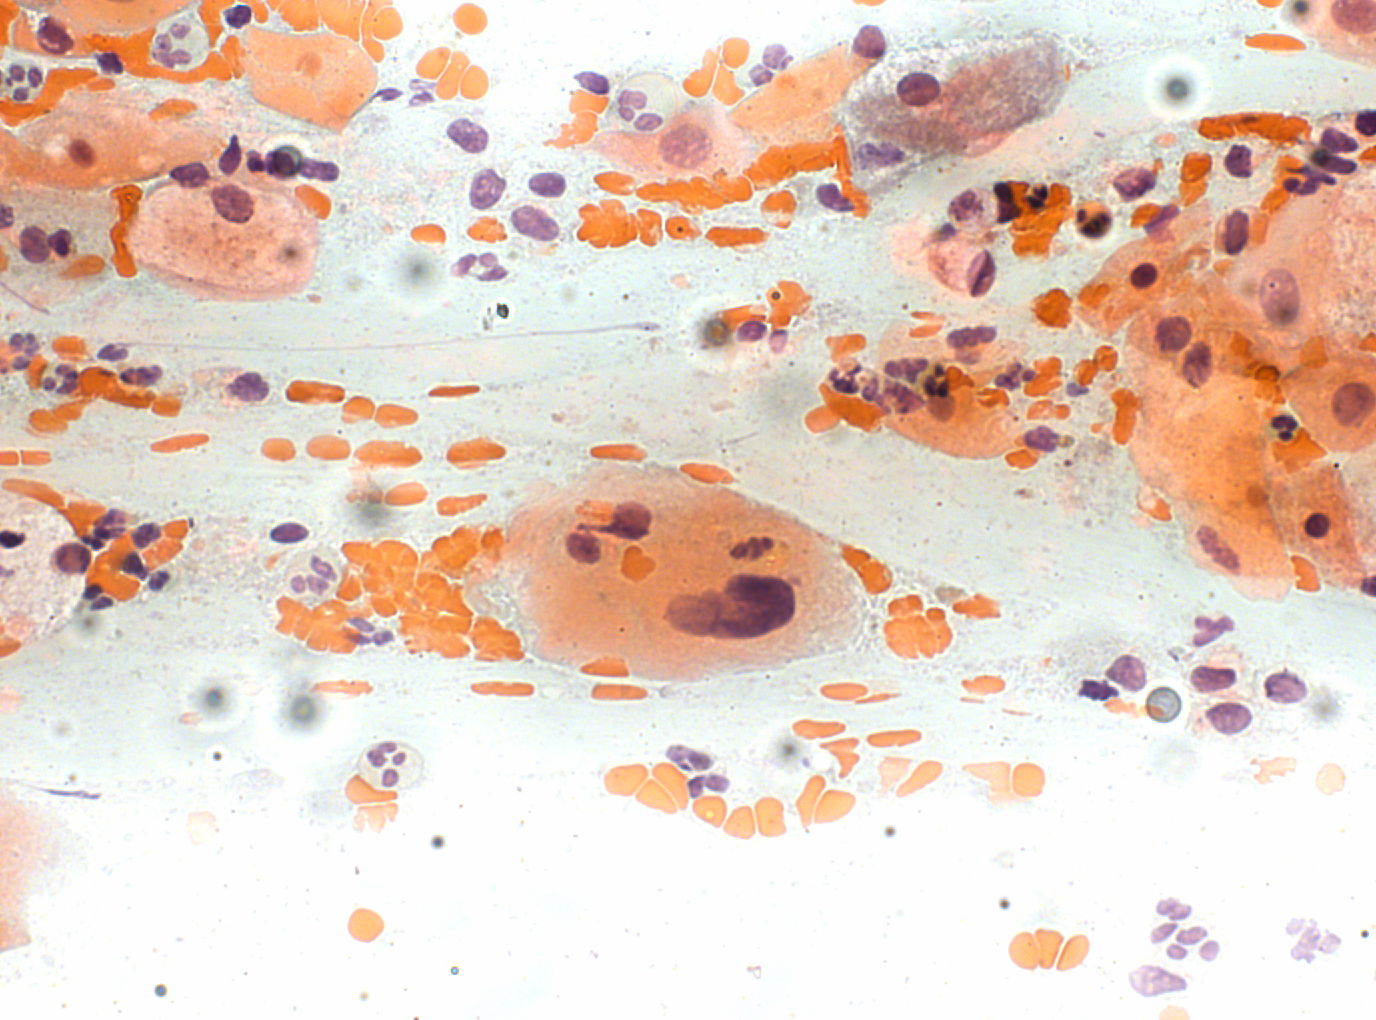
Cervical cytology (conventional smear), Papanicolaou stain.
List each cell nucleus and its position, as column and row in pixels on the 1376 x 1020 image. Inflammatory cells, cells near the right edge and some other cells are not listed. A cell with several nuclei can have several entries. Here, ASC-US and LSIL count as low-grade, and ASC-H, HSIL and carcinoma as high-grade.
Low-grade: column 752, row 609; column 688, row 616
NILM: column 58, row 37; column 869, row 43; column 920, row 83; column 688, row 144; column 85, row 156; column 239, row 198; column 1235, row 242; column 39, row 250; column 983, row 270; column 1145, row 275; column 1165, row 327; column 1199, row 360; column 943, row 405; column 627, row 519; column 587, row 549; column 79, row 556; column 1208, row 681; column 1222, row 718
Highest grade among these cells: low-grade range, ASC-US to LSIL.